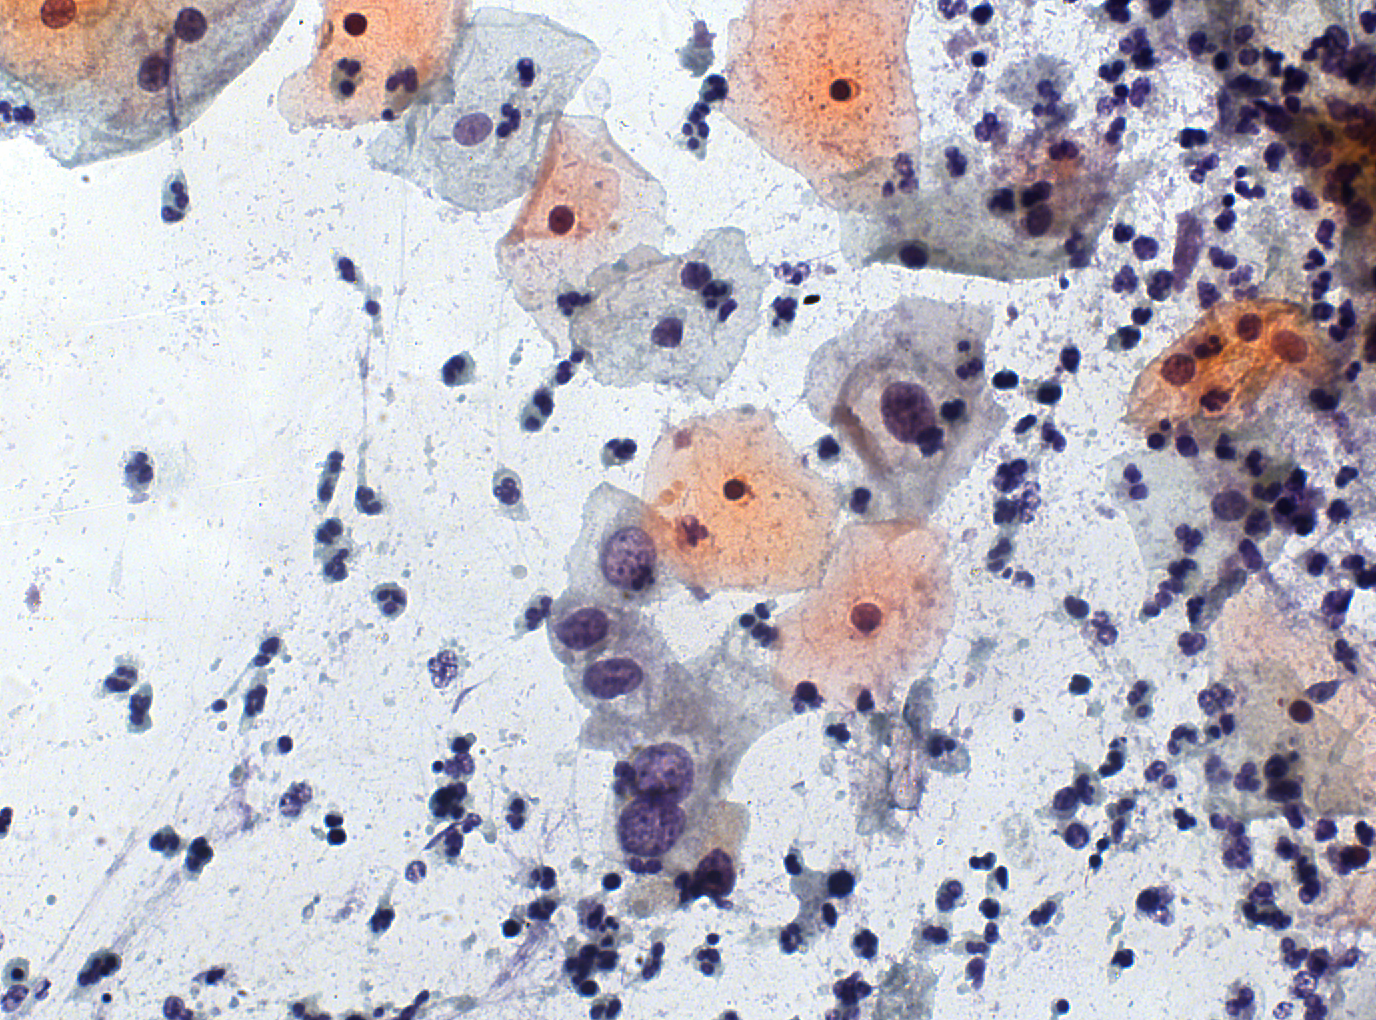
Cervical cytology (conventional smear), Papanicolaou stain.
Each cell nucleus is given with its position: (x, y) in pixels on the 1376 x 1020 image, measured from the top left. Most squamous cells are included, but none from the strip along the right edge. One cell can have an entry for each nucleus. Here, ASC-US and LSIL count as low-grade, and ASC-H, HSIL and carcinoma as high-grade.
Atypical or low-grade squamous change (ASC-US or LSIL): (903, 415); (623, 549); (579, 630); (629, 667); (663, 769); (658, 826); (717, 875)
NILM: (57, 17); (360, 23); (194, 25); (153, 70); (852, 84); (475, 133); (574, 218); (1039, 220); (1250, 331); (674, 333); (1183, 365); (738, 488); (1228, 501); (874, 610)
Most severe finding listed: low-grade (ASC-US or LSIL).